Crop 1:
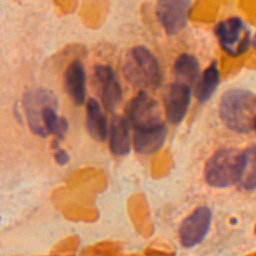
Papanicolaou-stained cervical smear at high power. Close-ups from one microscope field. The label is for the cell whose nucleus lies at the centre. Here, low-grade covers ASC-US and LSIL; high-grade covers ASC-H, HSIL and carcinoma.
Grade: NILM
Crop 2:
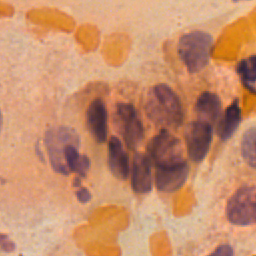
Grade: NILM